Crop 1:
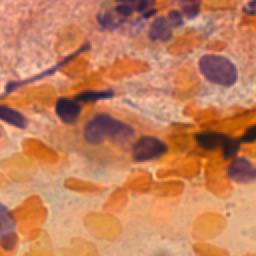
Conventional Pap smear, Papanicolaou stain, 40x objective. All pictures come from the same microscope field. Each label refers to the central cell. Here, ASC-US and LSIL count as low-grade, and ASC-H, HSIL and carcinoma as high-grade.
Seen here: NILM.
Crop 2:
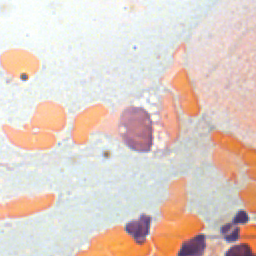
Seen here: NILM.